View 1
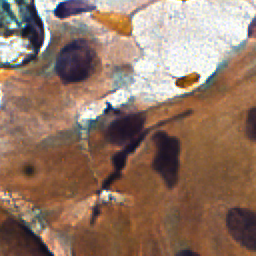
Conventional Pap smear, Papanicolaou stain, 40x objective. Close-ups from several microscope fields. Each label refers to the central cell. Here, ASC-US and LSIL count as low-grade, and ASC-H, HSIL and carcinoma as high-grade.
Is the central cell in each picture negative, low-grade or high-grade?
Classified as low-grade.
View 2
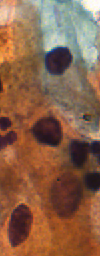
Classified as NILM.
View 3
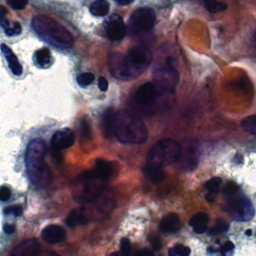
Classified as high-grade.
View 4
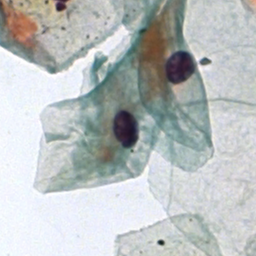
Interpretation: NILM.